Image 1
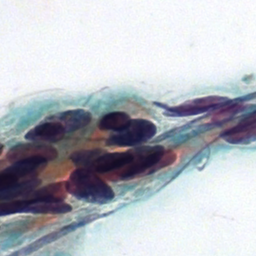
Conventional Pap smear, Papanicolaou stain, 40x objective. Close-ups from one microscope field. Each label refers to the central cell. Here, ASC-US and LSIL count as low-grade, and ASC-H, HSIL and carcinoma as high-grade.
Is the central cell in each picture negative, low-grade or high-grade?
Read as high-grade squamous abnormality (ASC-H, HSIL or carcinoma).
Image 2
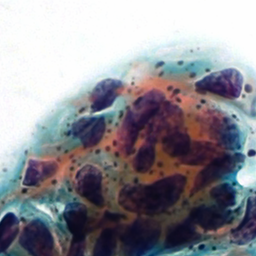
Interpretation: high-grade squamous abnormality (ASC-H, HSIL or carcinoma).
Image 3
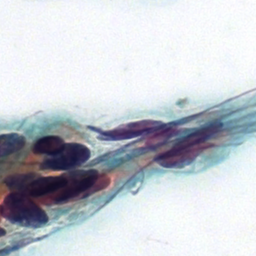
Interpretation: high-grade squamous abnormality (ASC-H, HSIL or carcinoma).
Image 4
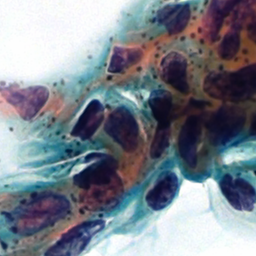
Interpretation: high-grade squamous abnormality (ASC-H, HSIL or carcinoma).
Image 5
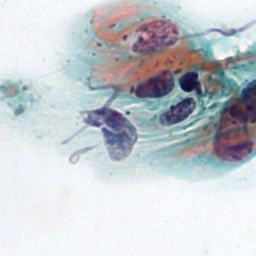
Classified as high-grade squamous abnormality (ASC-H, HSIL or carcinoma).
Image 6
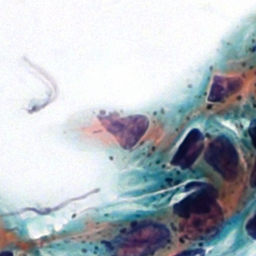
Classified as high-grade squamous abnormality (ASC-H, HSIL or carcinoma).
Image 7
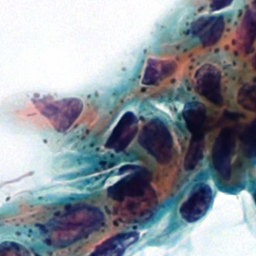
Interpretation: high-grade squamous abnormality (ASC-H, HSIL or carcinoma).
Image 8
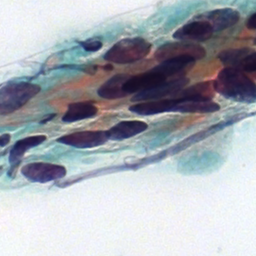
High-grade squamous abnormality (ASC-H, HSIL or carcinoma).